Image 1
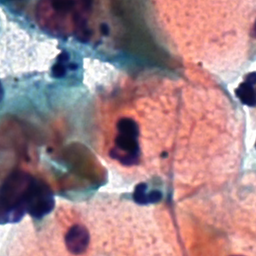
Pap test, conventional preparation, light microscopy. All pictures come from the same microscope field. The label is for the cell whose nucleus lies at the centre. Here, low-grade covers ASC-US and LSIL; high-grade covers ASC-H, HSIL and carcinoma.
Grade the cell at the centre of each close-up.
Classified as NILM.
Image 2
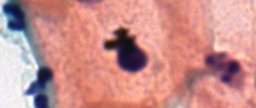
NILM.
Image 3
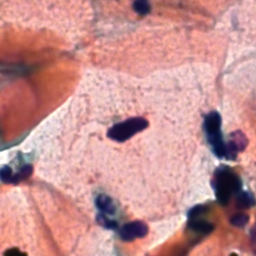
Interpretation: NILM.
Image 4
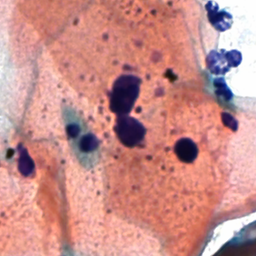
Read as NILM.
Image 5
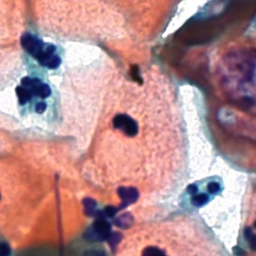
Seen here: NILM.
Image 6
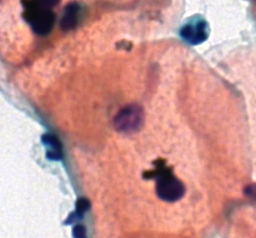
Interpretation: NILM.